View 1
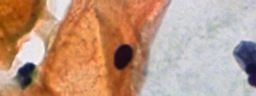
Conventional Pap smear, Papanicolaou stain, 40x objective.
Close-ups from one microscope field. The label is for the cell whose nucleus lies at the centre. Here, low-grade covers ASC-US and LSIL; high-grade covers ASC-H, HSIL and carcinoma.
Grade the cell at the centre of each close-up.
Read as negative for intraepithelial lesion or malignancy (NILM).
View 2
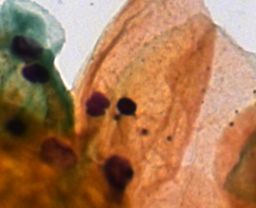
Classified as negative for intraepithelial lesion or malignancy (NILM).
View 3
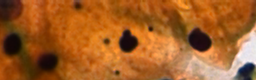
Read as negative for intraepithelial lesion or malignancy (NILM).
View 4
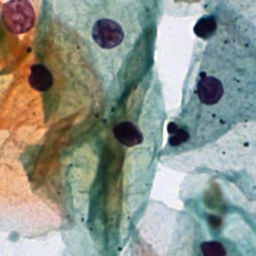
Read as negative for intraepithelial lesion or malignancy (NILM).
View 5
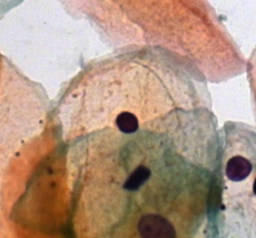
Classified as negative for intraepithelial lesion or malignancy (NILM).
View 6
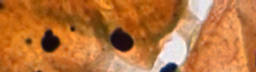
Interpretation: negative for intraepithelial lesion or malignancy (NILM).
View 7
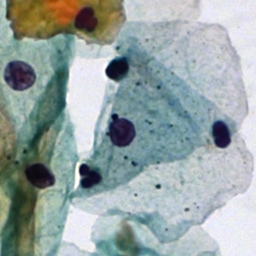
Negative for intraepithelial lesion or malignancy (NILM).
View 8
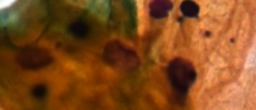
Seen here: negative for intraepithelial lesion or malignancy (NILM).